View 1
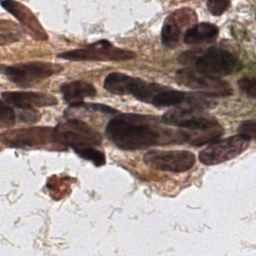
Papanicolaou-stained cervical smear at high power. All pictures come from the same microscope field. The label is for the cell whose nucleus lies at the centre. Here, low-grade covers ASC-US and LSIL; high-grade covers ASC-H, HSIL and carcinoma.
Grade: high-grade squamous abnormality (ASC-H, HSIL or carcinoma)
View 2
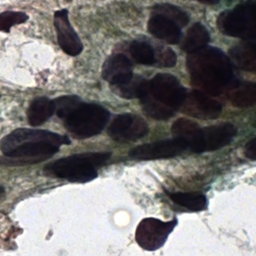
Grade: high-grade squamous abnormality (ASC-H, HSIL or carcinoma)
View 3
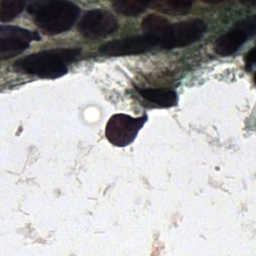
Grade: high-grade squamous abnormality (ASC-H, HSIL or carcinoma)
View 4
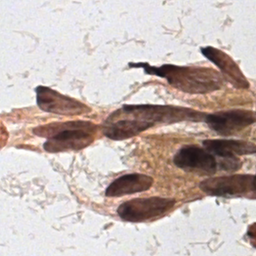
Grade: high-grade squamous abnormality (ASC-H, HSIL or carcinoma)